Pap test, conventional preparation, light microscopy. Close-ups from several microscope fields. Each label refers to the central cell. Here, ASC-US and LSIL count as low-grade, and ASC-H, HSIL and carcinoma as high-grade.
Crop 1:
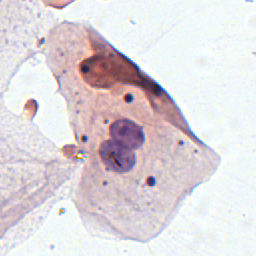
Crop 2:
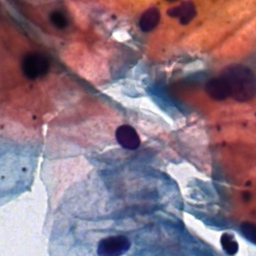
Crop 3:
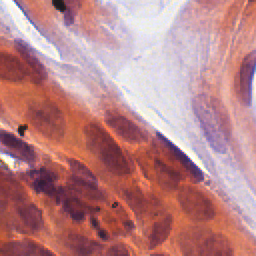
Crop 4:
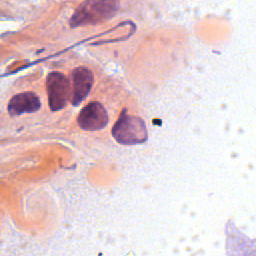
Crop 1: atypical or low-grade squamous change (ASC-US or LSIL)
Crop 2: NILM
Crop 3: atypical or low-grade squamous change (ASC-US or LSIL)
Crop 4: NILM